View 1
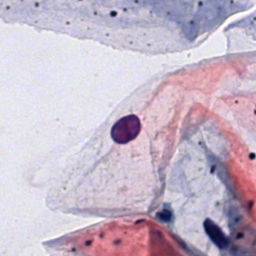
Cervical cytology (conventional smear), Papanicolaou stain.
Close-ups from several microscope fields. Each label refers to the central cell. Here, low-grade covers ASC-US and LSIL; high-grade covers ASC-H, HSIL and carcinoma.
Interpretation: NILM.
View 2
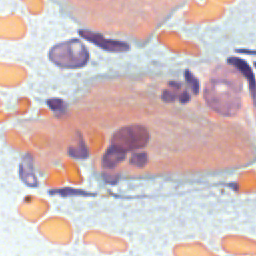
Classified as NILM.
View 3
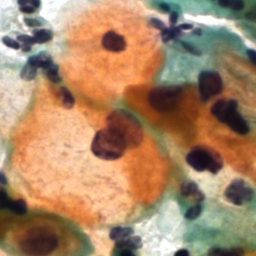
Read as NILM.
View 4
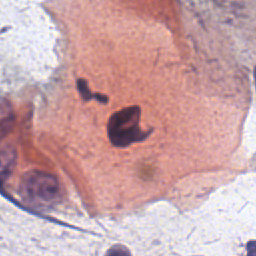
Interpretation: low-grade (ASC-US or LSIL).
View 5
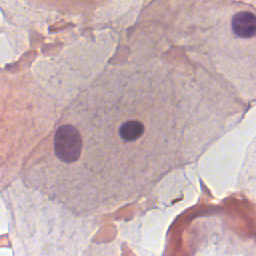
Classified as NILM.
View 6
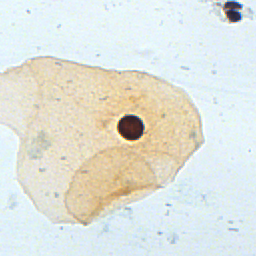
Read as NILM.